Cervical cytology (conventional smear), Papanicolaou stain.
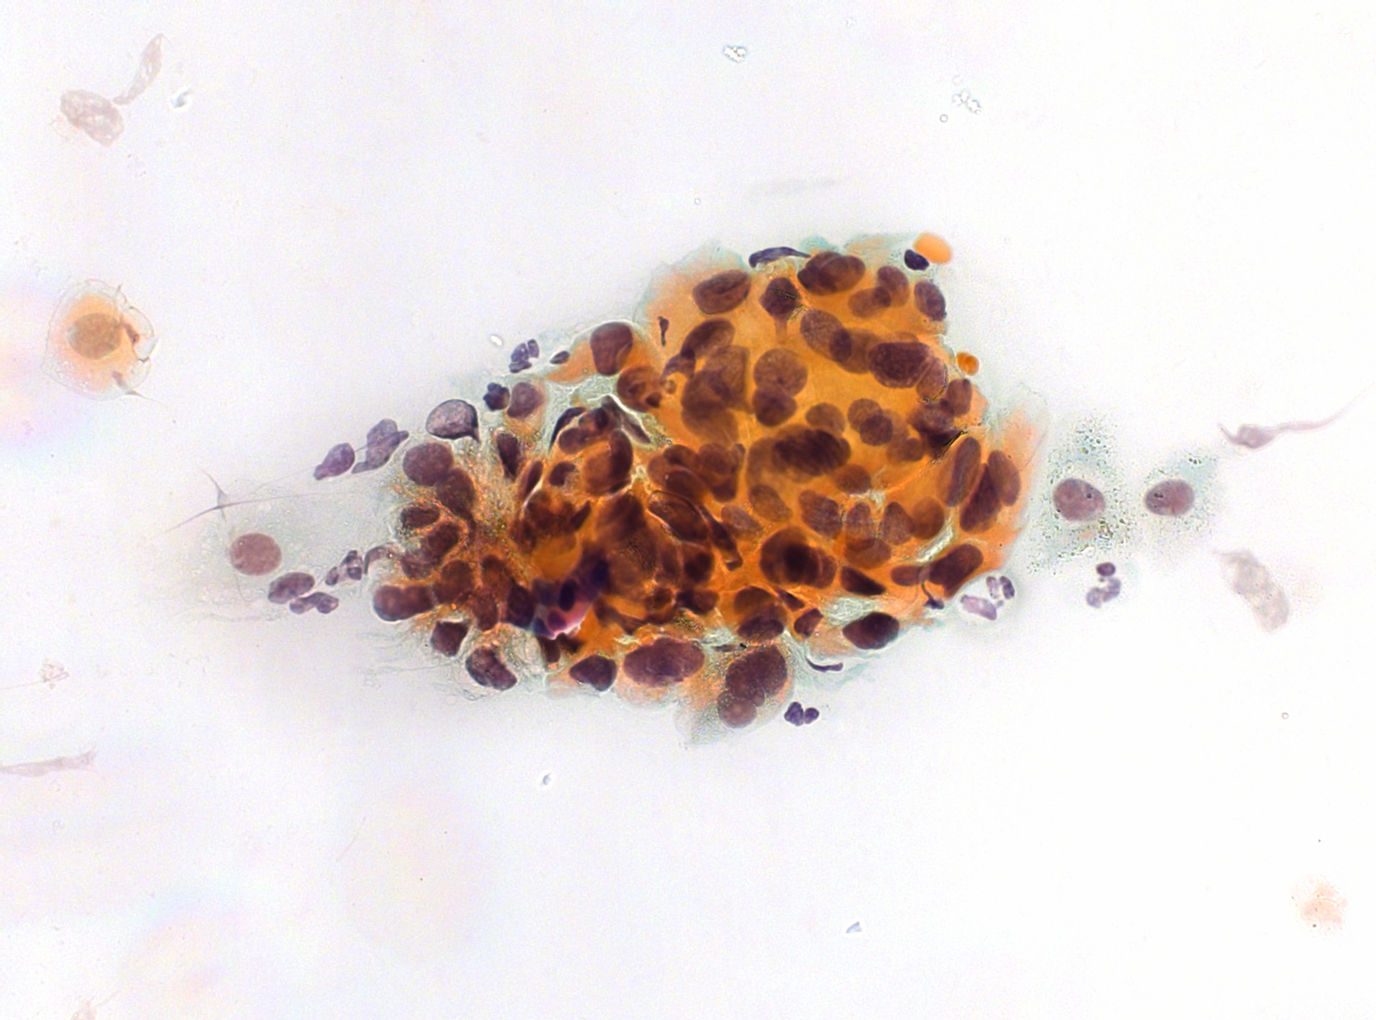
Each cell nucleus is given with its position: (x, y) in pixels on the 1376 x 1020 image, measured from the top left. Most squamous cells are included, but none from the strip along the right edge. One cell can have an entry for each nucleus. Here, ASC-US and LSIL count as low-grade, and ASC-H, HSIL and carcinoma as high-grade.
High-grade at (775, 247)
High-grade at (815, 265)
High-grade at (837, 269)
High-grade at (890, 276)
High-grade at (725, 292)
High-grade at (874, 295)
High-grade at (928, 300)
High-grade at (780, 301)
High-grade at (88, 332)
High-grade at (712, 333)
High-grade at (830, 334)
High-grade at (612, 347)
High-grade at (862, 353)
High-grade at (908, 364)
High-grade at (784, 369)
High-grade at (725, 374)
High-grade at (933, 382)
High-grade at (644, 389)
High-grade at (705, 390)
High-grade at (519, 397)
High-grade at (773, 400)
High-grade at (958, 402)
High-grade at (567, 415)
High-grade at (600, 418)
High-grade at (625, 418)
High-grade at (454, 423)
High-grade at (714, 424)
High-grade at (577, 437)
High-grade at (942, 443)
High-grade at (384, 447)
High-grade at (620, 447)
High-grade at (509, 455)
High-grade at (335, 459)
High-grade at (965, 462)
High-grade at (423, 463)
High-grade at (723, 465)
High-grade at (608, 472)
High-grade at (1002, 473)
High-grade at (675, 477)
High-grade at (530, 482)
High-grade at (460, 497)
High-grade at (1078, 498)
High-grade at (1168, 498)
High-grade at (985, 503)
High-grade at (767, 505)
High-grade at (420, 509)
High-grade at (683, 512)
High-grade at (928, 512)
High-grade at (822, 513)
High-grade at (578, 514)
High-grade at (433, 547)
High-grade at (787, 554)
High-grade at (958, 563)
High-grade at (914, 570)
High-grade at (495, 577)
High-grade at (857, 577)
High-grade at (294, 580)
High-grade at (455, 584)
High-grade at (319, 599)
High-grade at (789, 600)
High-grade at (523, 602)
High-grade at (700, 603)
High-grade at (393, 604)
High-grade at (483, 608)
High-grade at (809, 622)
High-grade at (760, 628)
High-grade at (877, 633)
High-grade at (449, 634)
High-grade at (672, 657)
High-grade at (772, 663)
High-grade at (647, 667)
High-grade at (599, 670)
High-grade at (740, 674)
High-grade at (497, 675)
High-grade at (739, 710)
Highest grade among these cells: high-grade squamous abnormality (ASC-H, HSIL or carcinoma).